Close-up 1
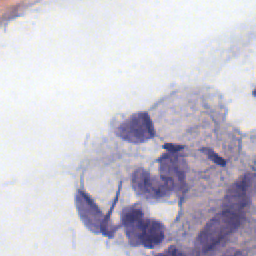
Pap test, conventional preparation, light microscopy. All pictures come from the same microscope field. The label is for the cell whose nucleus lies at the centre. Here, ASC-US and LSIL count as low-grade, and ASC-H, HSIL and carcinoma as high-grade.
Grade: NILM
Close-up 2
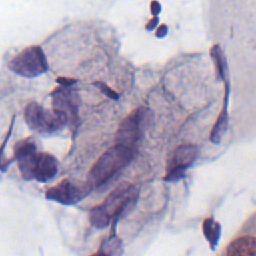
Grade: NILM
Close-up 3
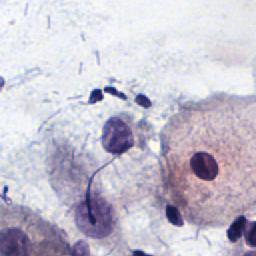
Grade: NILM